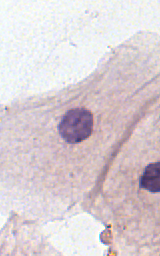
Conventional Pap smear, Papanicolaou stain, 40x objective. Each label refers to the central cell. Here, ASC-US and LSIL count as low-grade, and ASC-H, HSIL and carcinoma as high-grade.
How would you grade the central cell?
NILM.